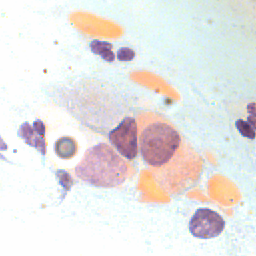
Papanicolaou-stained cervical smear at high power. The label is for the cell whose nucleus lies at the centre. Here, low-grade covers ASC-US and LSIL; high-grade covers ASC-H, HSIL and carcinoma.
Grade: negative (NILM)